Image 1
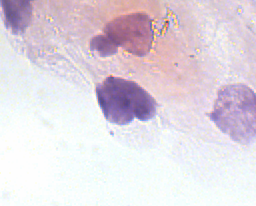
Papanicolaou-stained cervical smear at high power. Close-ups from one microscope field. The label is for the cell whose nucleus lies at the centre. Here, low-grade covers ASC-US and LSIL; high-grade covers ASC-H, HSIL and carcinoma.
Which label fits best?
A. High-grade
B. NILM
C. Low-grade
C. Low-grade
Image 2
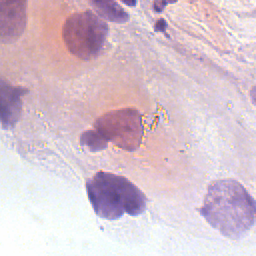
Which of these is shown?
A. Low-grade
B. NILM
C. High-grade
A. Low-grade